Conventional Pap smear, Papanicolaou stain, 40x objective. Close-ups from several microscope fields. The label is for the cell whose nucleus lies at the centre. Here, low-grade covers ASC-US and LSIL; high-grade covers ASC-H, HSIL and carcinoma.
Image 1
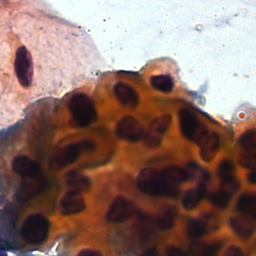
Read as low-grade.
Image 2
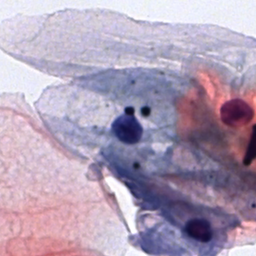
Classified as negative for intraepithelial lesion or malignancy (NILM).
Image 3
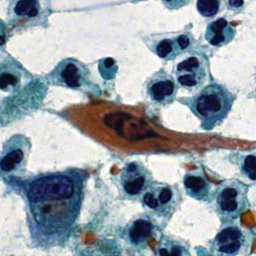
Read as high-grade (ASC-H or worse).
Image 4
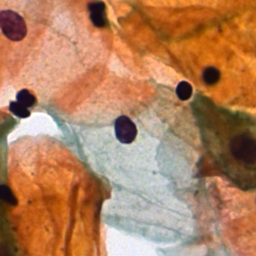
Negative for intraepithelial lesion or malignancy (NILM).
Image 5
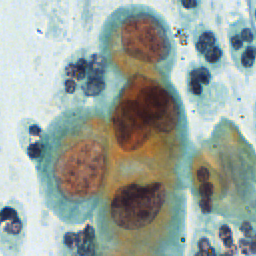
Read as high-grade (ASC-H or worse).
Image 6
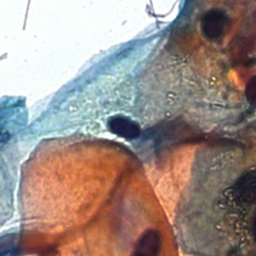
Interpretation: negative for intraepithelial lesion or malignancy (NILM).